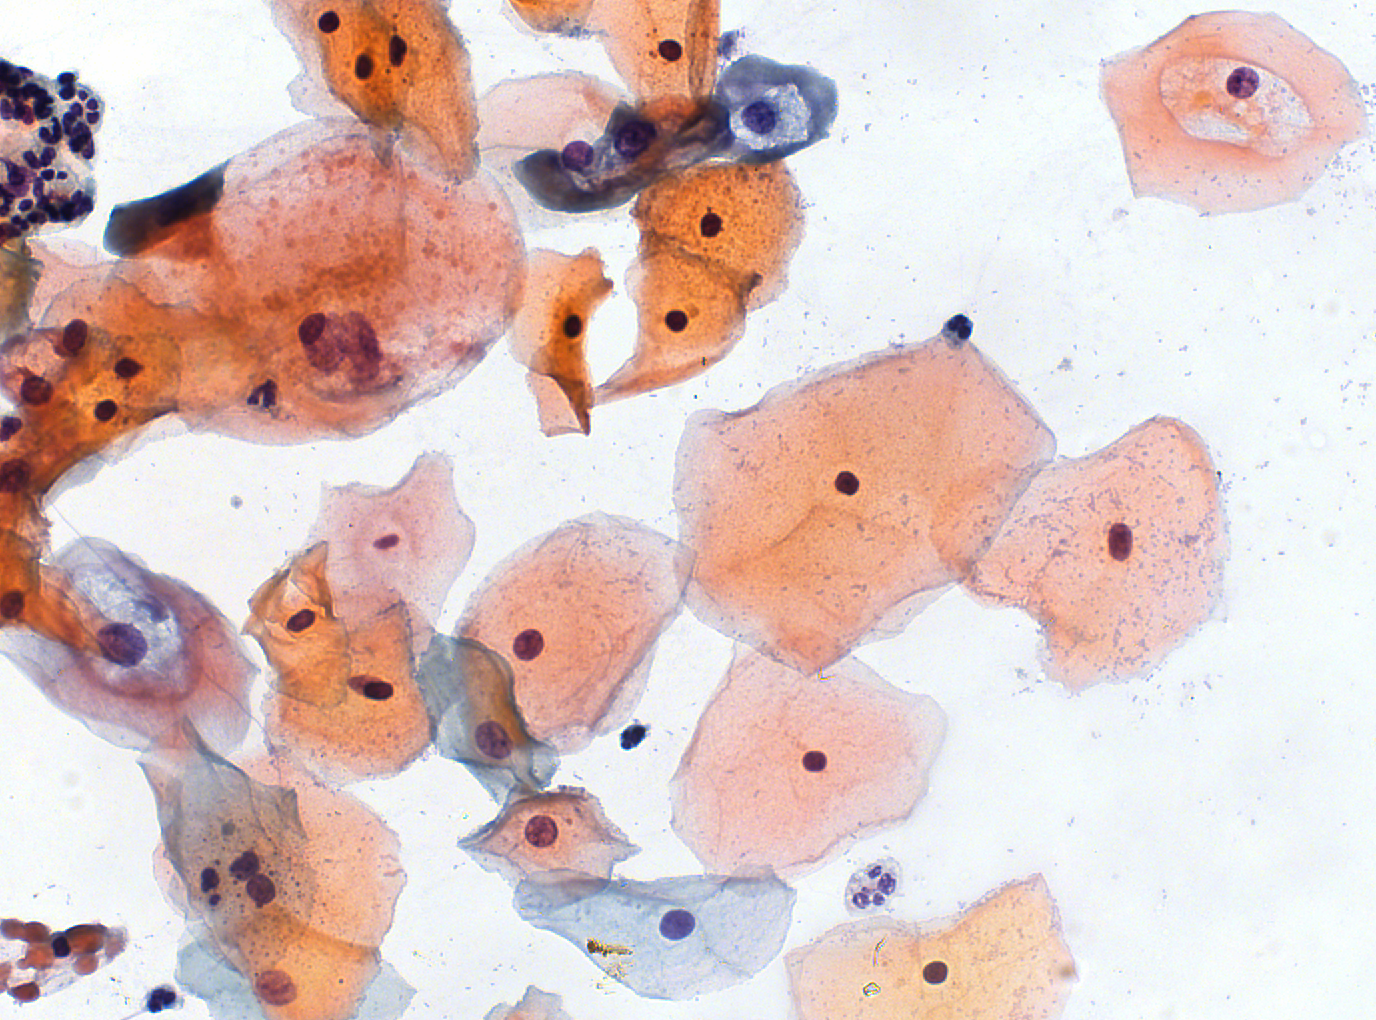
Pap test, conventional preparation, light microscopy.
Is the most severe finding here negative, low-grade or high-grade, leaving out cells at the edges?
Low-grade range, ASC-US to LSIL.
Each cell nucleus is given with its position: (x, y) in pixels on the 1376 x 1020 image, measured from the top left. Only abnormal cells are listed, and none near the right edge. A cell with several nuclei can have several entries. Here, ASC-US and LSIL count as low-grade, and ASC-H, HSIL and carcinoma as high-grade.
1. Low-grade: (1237, 90)
2. Low-grade: (758, 124)
3. Low-grade: (633, 143)
4. Low-grade: (323, 344)
5. Low-grade: (352, 344)
6. Low-grade: (115, 645)